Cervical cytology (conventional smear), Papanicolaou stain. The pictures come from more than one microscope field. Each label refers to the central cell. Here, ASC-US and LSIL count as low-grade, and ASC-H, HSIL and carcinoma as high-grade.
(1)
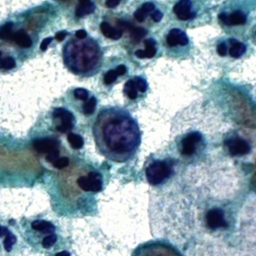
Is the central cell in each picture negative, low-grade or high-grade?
Interpretation: high-grade (ASC-H or worse).
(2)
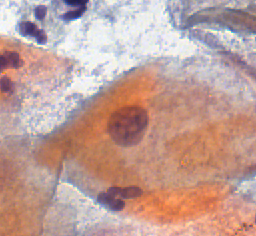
Read as negative (NILM).
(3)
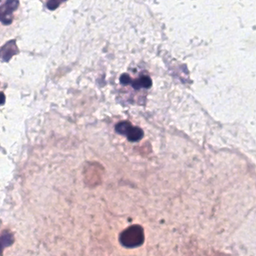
Read as negative (NILM).
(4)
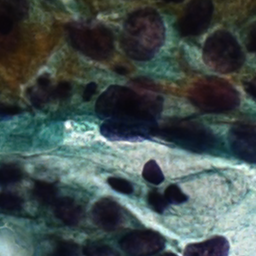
Interpretation: high-grade (ASC-H or worse).